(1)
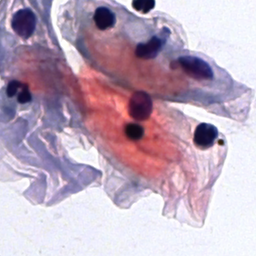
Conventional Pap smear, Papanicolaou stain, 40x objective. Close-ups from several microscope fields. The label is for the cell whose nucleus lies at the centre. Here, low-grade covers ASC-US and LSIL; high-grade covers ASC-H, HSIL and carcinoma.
Interpretation: negative (NILM).
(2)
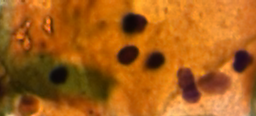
Negative (NILM).
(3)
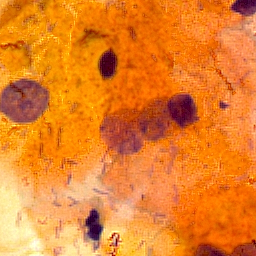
Negative (NILM).
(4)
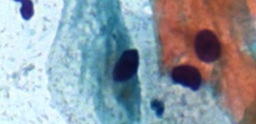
Seen here: negative (NILM).